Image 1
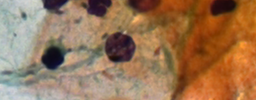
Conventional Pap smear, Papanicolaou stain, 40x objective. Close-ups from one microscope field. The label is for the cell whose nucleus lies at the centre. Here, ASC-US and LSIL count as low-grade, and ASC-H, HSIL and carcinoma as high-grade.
NILM.
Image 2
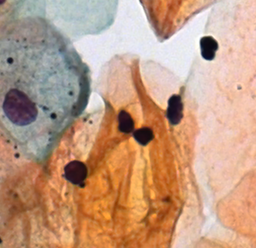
Read as NILM.